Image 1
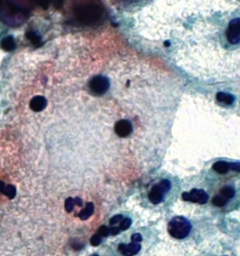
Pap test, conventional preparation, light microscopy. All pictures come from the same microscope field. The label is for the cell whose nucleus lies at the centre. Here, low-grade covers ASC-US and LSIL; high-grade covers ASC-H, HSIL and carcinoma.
Seen here: negative (NILM).
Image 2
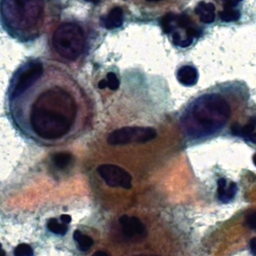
Classified as low-grade range, ASC-US to LSIL.
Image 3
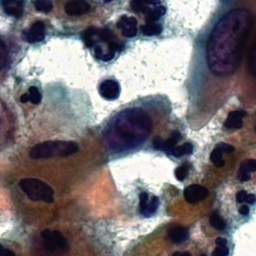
High-grade (ASC-H or worse).